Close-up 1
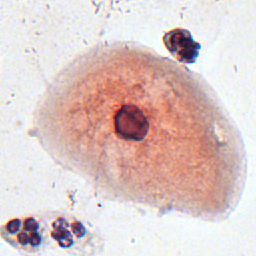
Pap test, conventional preparation, light microscopy.
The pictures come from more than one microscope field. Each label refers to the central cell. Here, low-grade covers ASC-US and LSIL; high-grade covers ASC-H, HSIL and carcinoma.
Classified as negative for intraepithelial lesion or malignancy (NILM).
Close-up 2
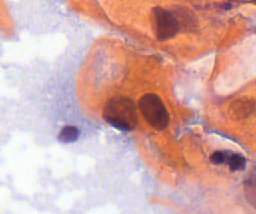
Seen here: negative for intraepithelial lesion or malignancy (NILM).
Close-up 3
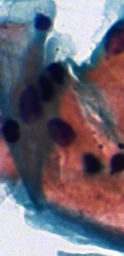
Seen here: negative for intraepithelial lesion or malignancy (NILM).
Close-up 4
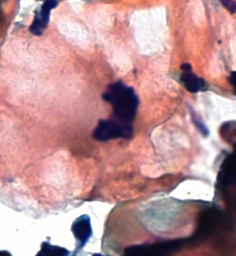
Atypical or low-grade squamous change (ASC-US or LSIL).
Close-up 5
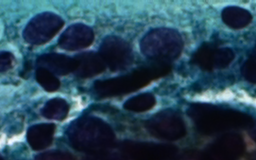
Read as high-grade squamous abnormality (ASC-H, HSIL or carcinoma).
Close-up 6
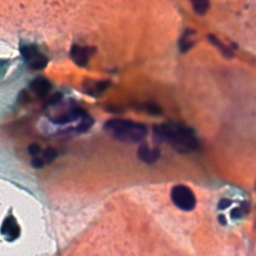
Read as negative for intraepithelial lesion or malignancy (NILM).